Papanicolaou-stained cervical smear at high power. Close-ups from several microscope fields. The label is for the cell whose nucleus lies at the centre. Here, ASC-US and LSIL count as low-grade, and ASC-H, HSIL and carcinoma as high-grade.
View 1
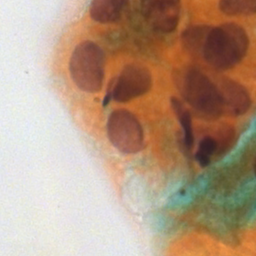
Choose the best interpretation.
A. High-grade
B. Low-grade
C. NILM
A. High-grade
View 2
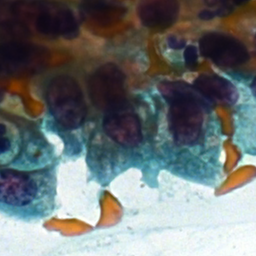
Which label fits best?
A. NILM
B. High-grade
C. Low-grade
B. High-grade
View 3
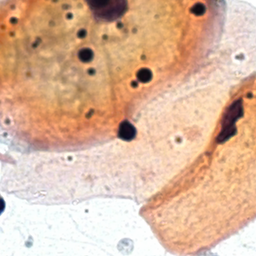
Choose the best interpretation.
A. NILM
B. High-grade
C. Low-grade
A. NILM